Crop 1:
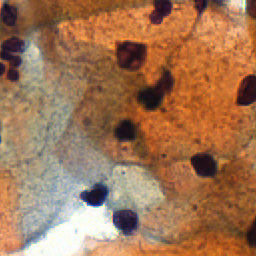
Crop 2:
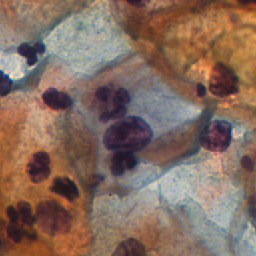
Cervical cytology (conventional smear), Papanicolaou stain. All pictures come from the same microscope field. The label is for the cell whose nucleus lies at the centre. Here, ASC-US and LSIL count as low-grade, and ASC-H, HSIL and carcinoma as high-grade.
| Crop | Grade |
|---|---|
| 1 | negative (NILM) |
| 2 | negative (NILM) |